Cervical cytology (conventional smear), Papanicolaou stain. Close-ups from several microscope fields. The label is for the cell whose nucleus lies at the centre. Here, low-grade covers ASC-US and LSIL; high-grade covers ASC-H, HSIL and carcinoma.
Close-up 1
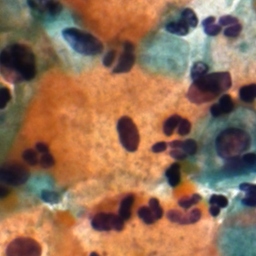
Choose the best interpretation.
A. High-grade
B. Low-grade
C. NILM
C. NILM
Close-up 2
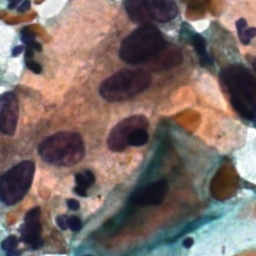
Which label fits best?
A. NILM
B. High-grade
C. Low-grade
B. High-grade